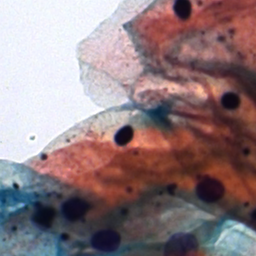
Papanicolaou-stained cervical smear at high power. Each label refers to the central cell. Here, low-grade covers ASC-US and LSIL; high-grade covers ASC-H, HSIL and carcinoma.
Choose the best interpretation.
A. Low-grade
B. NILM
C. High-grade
B. NILM